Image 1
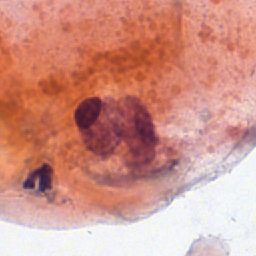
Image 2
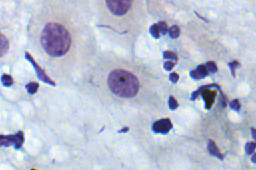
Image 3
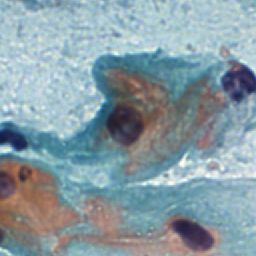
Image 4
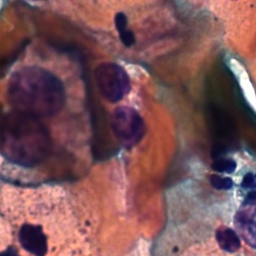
Pap test, conventional preparation, light microscopy.
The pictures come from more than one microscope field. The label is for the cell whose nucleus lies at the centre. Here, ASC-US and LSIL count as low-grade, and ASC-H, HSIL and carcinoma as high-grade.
Image 1: atypical or low-grade squamous change (ASC-US or LSIL)
Image 2: NILM
Image 3: NILM
Image 4: atypical or low-grade squamous change (ASC-US or LSIL)